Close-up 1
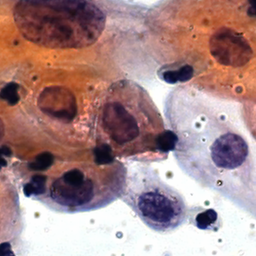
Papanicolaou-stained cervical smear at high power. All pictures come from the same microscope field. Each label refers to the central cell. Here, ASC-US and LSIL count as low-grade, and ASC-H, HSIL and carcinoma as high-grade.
Low-grade range, ASC-US to LSIL.
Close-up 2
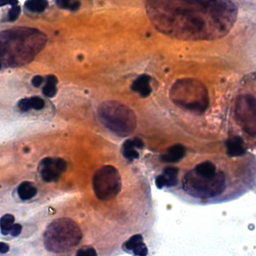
Seen here: negative for intraepithelial lesion or malignancy (NILM).
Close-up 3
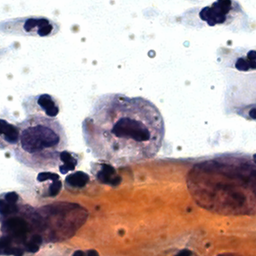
Negative for intraepithelial lesion or malignancy (NILM).
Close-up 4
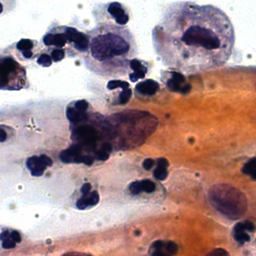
Low-grade range, ASC-US to LSIL.
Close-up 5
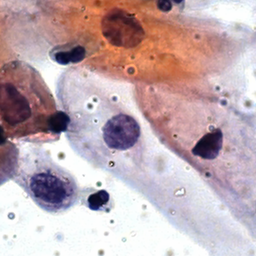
Classified as negative for intraepithelial lesion or malignancy (NILM).